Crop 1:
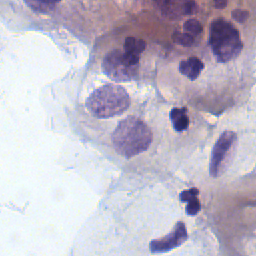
Papanicolaou-stained cervical smear at high power.
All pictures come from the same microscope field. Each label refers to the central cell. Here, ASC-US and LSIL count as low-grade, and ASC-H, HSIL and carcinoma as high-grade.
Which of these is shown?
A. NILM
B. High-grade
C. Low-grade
C. Low-grade
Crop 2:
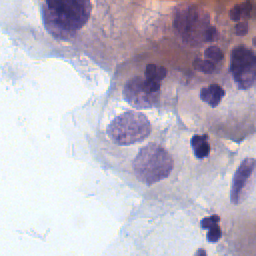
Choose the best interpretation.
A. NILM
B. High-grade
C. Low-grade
C. Low-grade